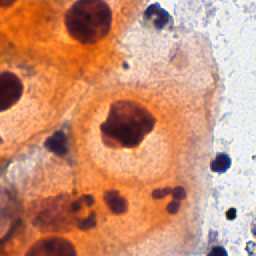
Papanicolaou-stained cervical smear at high power.
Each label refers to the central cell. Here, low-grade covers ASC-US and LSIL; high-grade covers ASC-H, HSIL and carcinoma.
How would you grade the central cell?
Seen here: low-grade.